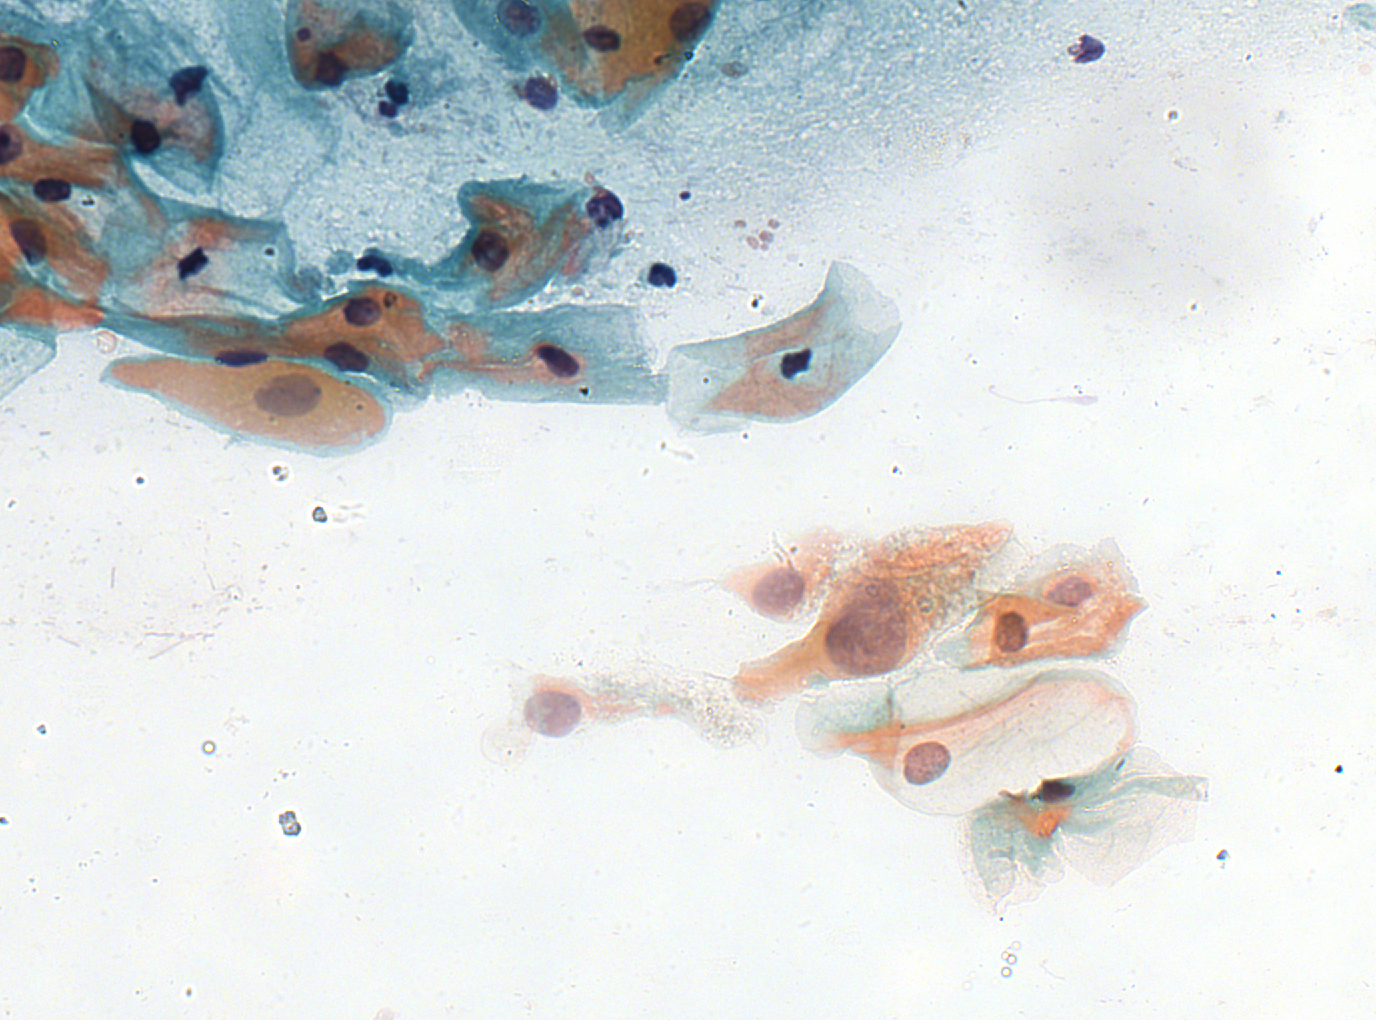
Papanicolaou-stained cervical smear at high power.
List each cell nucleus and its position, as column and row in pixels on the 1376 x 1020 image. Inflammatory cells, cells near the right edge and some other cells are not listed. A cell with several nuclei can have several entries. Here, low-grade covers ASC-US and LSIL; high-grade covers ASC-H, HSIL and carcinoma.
NILM at column 530, row 20
NILM at column 687, row 25
NILM at column 599, row 42
NILM at column 334, row 58
NILM at column 532, row 88
NILM at column 153, row 144
NILM at column 57, row 185
NILM at column 35, row 244
NILM at column 493, row 254
NILM at column 214, row 264
NILM at column 362, row 307
NILM at column 349, row 354
NILM at column 792, row 354
NILM at column 558, row 357
Low-grade at column 295, row 395
NILM at column 782, row 594
NILM at column 1065, row 600
NILM at column 1005, row 623
Low-grade at column 868, row 638
NILM at column 928, row 760
NILM at column 1064, row 792
Highest grade among these cells: low-grade (ASC-US or LSIL).